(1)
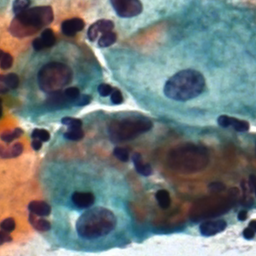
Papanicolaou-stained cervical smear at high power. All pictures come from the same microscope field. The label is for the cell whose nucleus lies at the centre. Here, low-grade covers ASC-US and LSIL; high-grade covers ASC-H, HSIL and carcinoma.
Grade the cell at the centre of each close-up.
Seen here: negative (NILM).
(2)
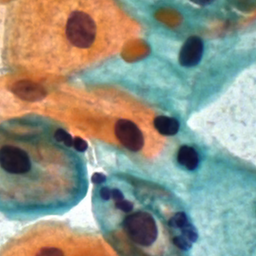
Negative (NILM).
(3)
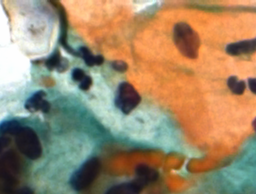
Classified as negative (NILM).
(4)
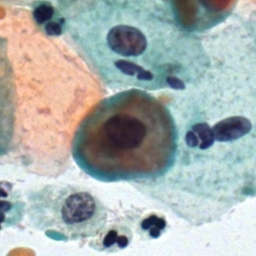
Classified as negative (NILM).